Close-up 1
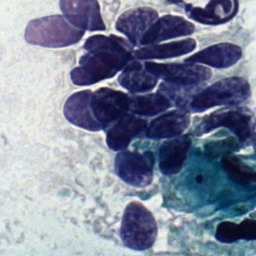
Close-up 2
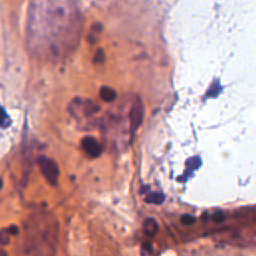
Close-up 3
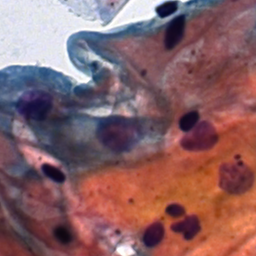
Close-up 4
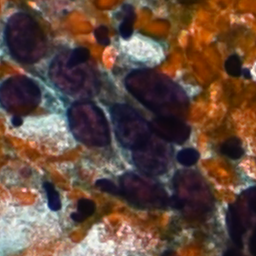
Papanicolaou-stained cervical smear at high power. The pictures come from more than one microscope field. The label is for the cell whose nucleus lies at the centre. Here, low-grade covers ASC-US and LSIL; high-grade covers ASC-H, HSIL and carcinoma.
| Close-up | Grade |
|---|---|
| 1 | high-grade range, ASC-H to squamous cell carcinoma |
| 2 | low-grade (ASC-US or LSIL) |
| 3 | NILM |
| 4 | high-grade range, ASC-H to squamous cell carcinoma |